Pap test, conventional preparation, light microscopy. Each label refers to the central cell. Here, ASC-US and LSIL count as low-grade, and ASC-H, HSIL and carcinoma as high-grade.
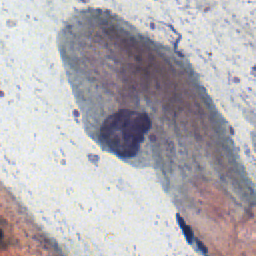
Low-grade.